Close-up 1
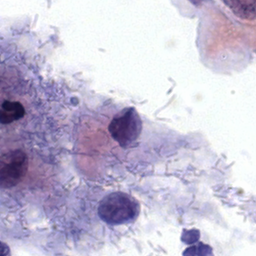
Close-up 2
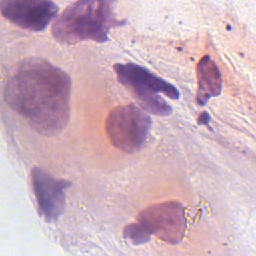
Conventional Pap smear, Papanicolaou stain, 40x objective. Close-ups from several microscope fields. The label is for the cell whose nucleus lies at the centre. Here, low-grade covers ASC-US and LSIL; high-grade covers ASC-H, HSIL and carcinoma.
Close-up 1: negative for intraepithelial lesion or malignancy (NILM)
Close-up 2: low-grade (ASC-US or LSIL)